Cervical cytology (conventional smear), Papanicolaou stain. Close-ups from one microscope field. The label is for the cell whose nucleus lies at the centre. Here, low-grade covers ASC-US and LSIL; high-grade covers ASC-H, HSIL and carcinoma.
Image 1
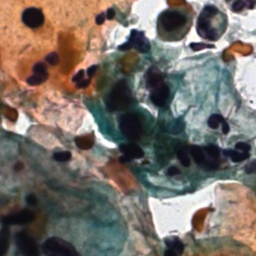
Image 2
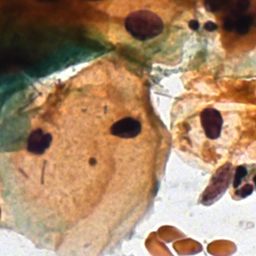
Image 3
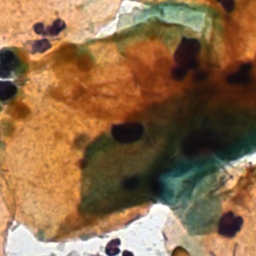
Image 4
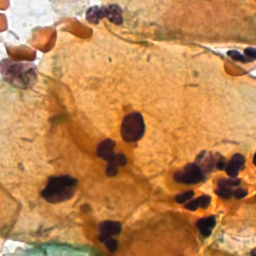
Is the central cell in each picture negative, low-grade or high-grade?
Image 1: negative (NILM)
Image 2: negative (NILM)
Image 3: negative (NILM)
Image 4: negative (NILM)